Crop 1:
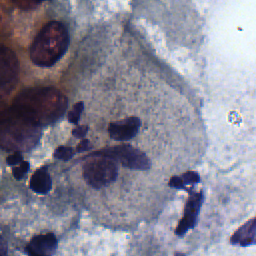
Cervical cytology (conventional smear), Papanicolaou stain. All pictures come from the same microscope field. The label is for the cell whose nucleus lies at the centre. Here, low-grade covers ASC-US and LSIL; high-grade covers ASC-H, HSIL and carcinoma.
Interpretation: NILM.
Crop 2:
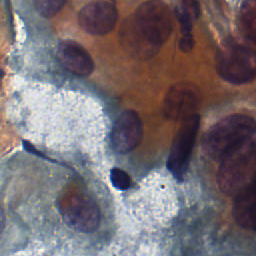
Seen here: low-grade.
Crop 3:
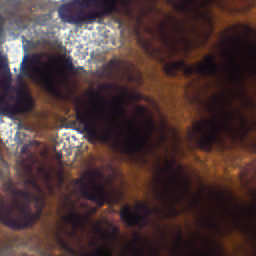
Seen here: high-grade.
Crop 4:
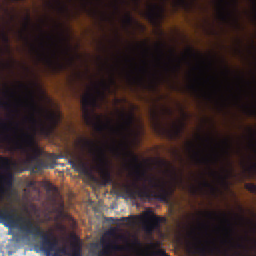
Interpretation: high-grade.